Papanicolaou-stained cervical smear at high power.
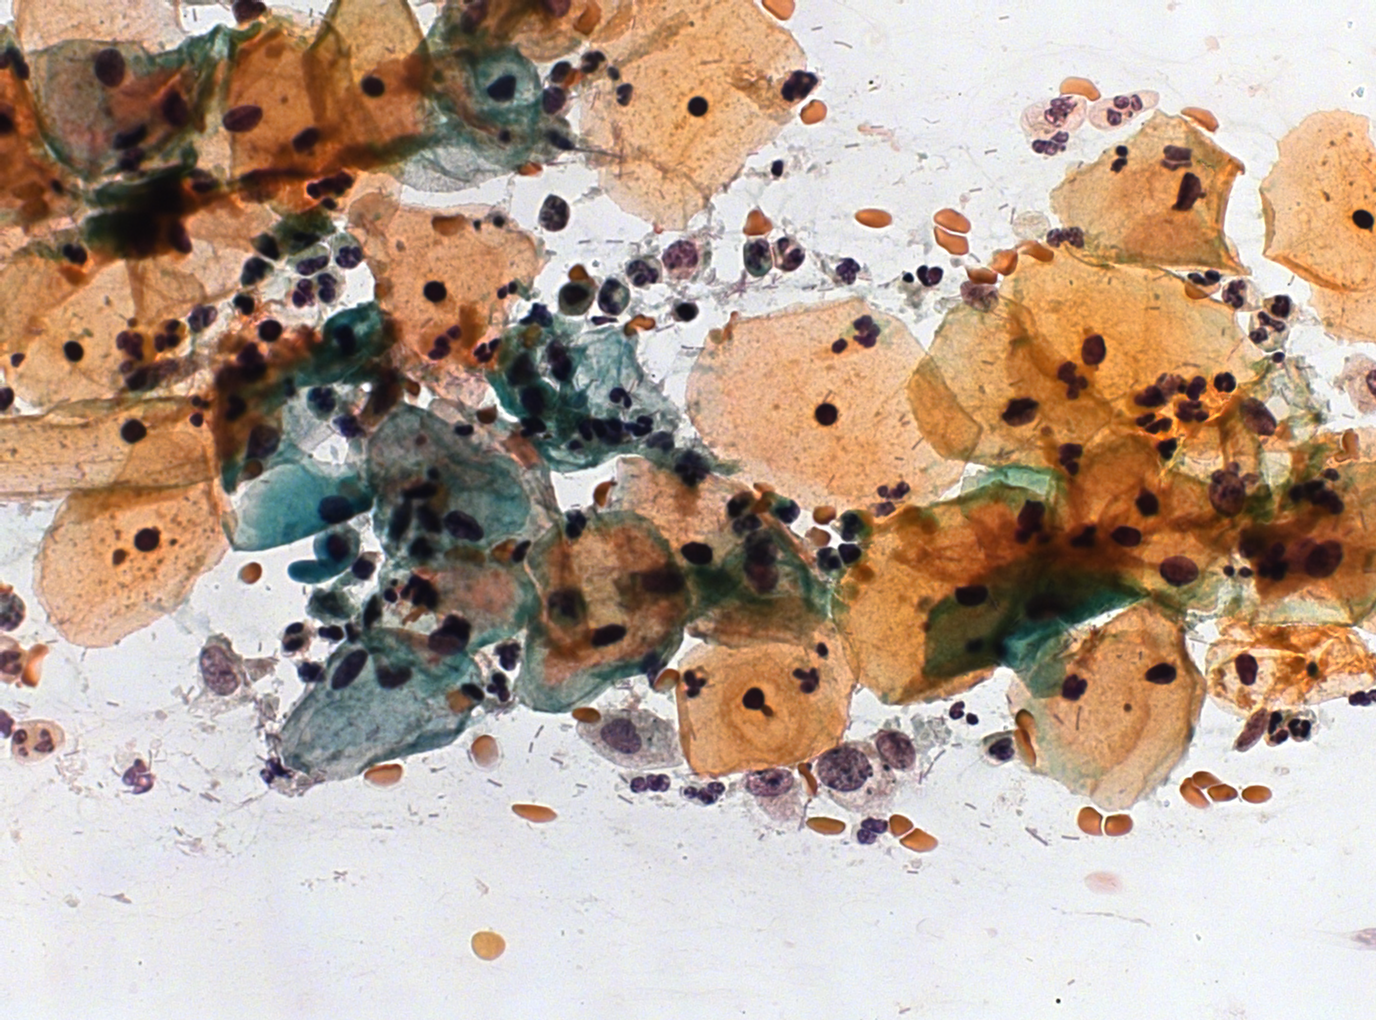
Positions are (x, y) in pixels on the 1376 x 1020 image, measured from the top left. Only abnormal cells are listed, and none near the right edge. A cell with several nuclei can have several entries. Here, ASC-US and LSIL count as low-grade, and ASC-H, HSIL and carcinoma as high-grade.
High-grade range, ASC-H to squamous cell carcinoma: (221, 668); (615, 736); (900, 746); (848, 766); (777, 776)
Highest grade among these cells: high-grade (ASC-H or worse).